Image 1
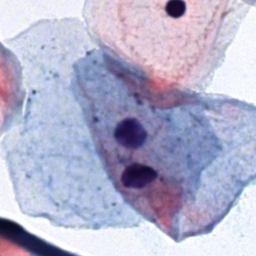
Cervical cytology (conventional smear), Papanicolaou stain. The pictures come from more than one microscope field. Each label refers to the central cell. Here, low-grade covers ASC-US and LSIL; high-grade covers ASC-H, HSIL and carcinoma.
Read as NILM.
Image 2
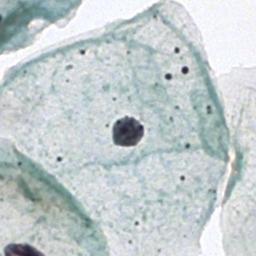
Classified as NILM.
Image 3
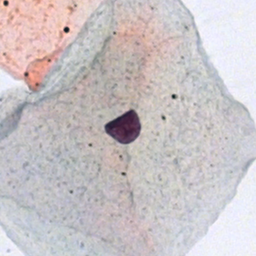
NILM.
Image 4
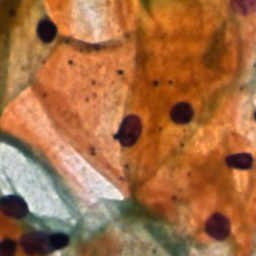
Interpretation: NILM.
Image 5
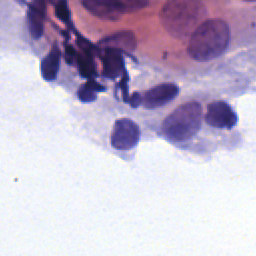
Classified as NILM.